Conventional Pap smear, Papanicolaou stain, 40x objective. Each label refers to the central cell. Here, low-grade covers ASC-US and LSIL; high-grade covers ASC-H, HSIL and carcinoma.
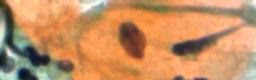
Read as NILM.